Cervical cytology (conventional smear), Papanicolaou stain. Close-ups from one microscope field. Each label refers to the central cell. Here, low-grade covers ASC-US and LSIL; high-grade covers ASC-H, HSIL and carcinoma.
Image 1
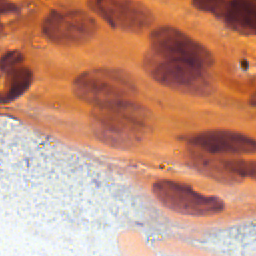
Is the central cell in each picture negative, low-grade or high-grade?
Interpretation: atypical or low-grade squamous change (ASC-US or LSIL).
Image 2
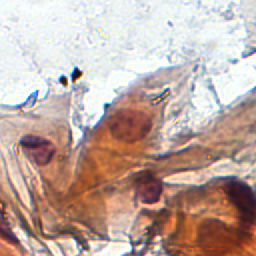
Negative (NILM).
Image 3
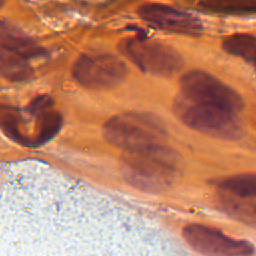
Atypical or low-grade squamous change (ASC-US or LSIL).
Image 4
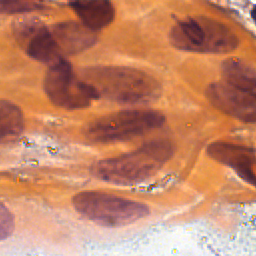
Classified as atypical or low-grade squamous change (ASC-US or LSIL).
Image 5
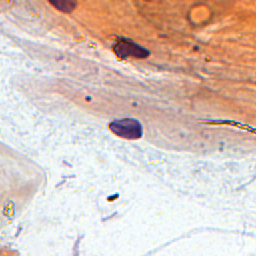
Interpretation: negative (NILM).
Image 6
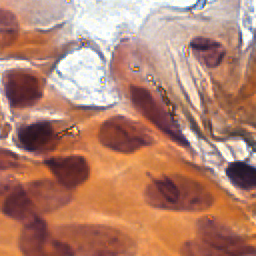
Classified as atypical or low-grade squamous change (ASC-US or LSIL).